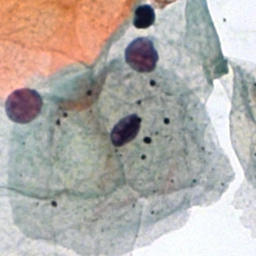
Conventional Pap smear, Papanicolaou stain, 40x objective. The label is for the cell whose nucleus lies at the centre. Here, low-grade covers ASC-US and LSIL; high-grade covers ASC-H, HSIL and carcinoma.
Read as negative (NILM).